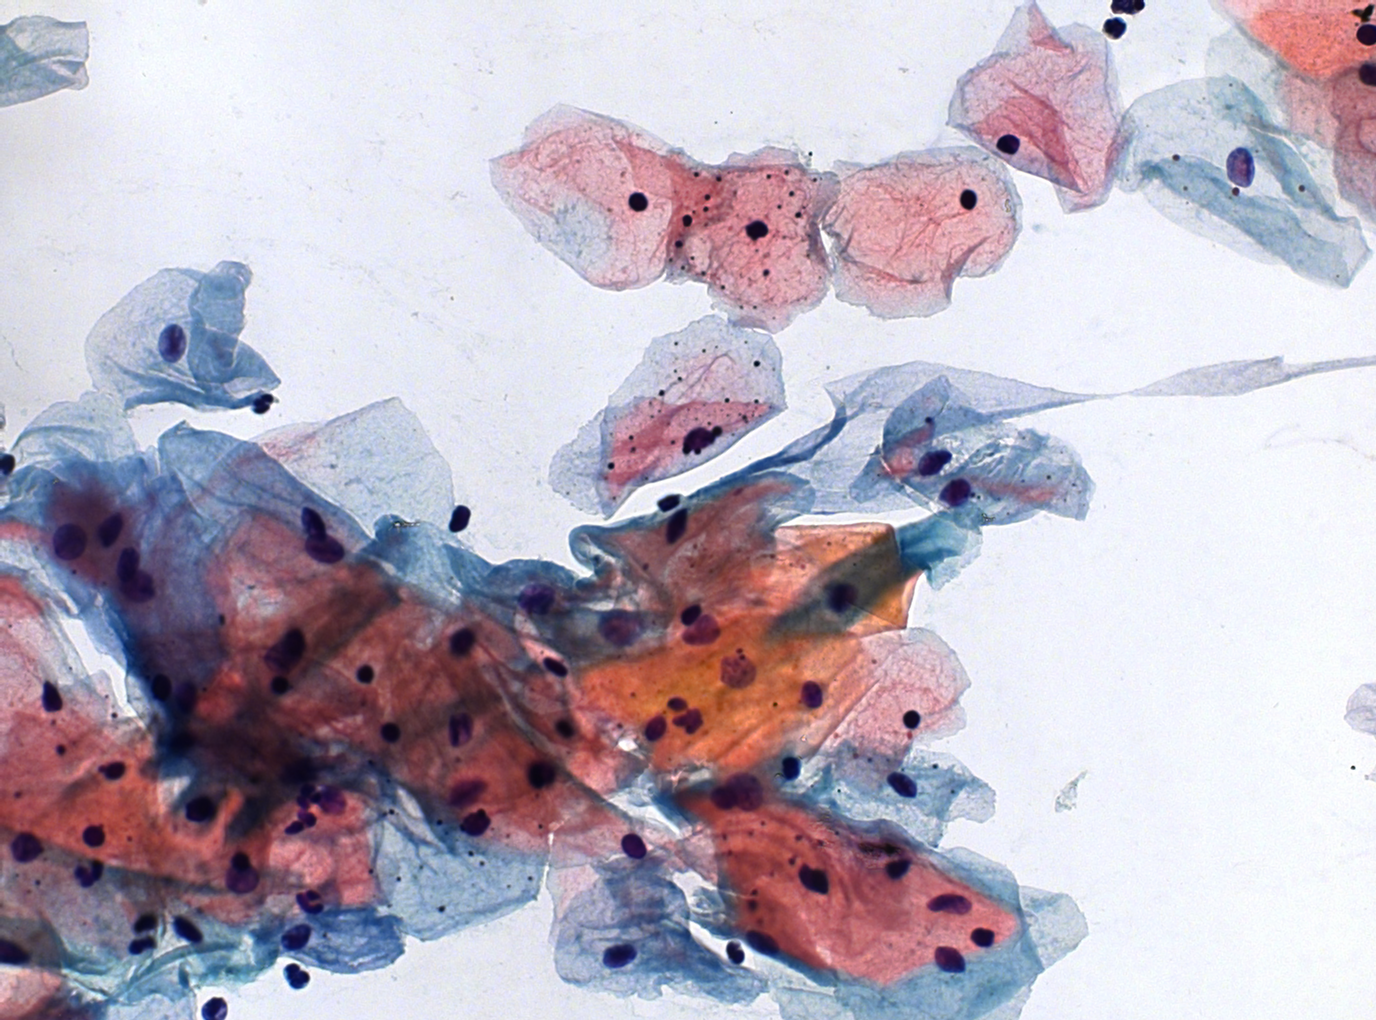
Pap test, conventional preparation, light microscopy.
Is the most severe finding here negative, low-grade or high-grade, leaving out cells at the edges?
NILM.
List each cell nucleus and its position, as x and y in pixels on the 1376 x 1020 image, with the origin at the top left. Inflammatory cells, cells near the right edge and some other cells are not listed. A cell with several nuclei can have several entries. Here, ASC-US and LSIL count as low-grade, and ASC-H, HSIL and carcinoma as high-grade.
- x=1003, y=145: NILM
- x=1243, y=170: NILM
- x=965, y=193: NILM
- x=639, y=199: NILM
- x=752, y=230: NILM
- x=179, y=335: NILM
- x=707, y=436: NILM
- x=932, y=465: NILM
- x=958, y=496: NILM
- x=668, y=521: NILM
- x=319, y=522: NILM
- x=114, y=524: NILM
- x=73, y=536: NILM
- x=328, y=544: NILM
- x=128, y=562: NILM
- x=142, y=580: NILM
- x=847, y=592: NILM
- x=532, y=597: NILM
- x=630, y=622: NILM
- x=698, y=624: NILM
- x=465, y=630: NILM
- x=294, y=642: NILM
- x=370, y=666: NILM
- x=745, y=669: NILM
- x=164, y=677: NILM
- x=53, y=696: NILM
- x=812, y=696: NILM
- x=915, y=716: NILM
- x=389, y=720: NILM
- x=474, y=724: NILM
- x=662, y=726: NILM
- x=110, y=765: NILM
- x=795, y=766: NILM
- x=542, y=769: NILM
- x=903, y=776: NILM
- x=467, y=784: NILM
- x=742, y=789: NILM
- x=347, y=796: NILM
- x=718, y=801: NILM
- x=203, y=804: NILM
- x=472, y=818: NILM
- x=96, y=831: NILM
- x=634, y=837: NILM
- x=28, y=847: NILM
- x=893, y=866: NILM
- x=243, y=870: NILM
- x=814, y=878: NILM
- x=953, y=900: NILM
- x=186, y=930: NILM
- x=294, y=930: NILM
- x=983, y=932: NILM
- x=616, y=952: NILM
- x=946, y=955: NILM
Listed nuclei by grade: 53 NILM.